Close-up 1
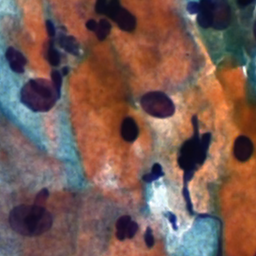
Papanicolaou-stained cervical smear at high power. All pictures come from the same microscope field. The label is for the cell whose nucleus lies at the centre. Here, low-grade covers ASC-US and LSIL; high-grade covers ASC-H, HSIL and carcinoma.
Interpretation: negative (NILM).
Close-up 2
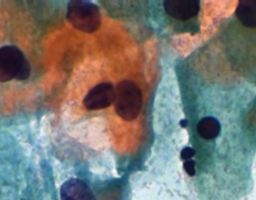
Interpretation: negative (NILM).
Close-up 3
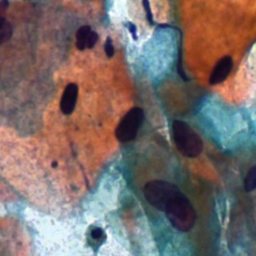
Negative (NILM).
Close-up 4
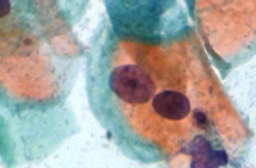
Classified as negative (NILM).
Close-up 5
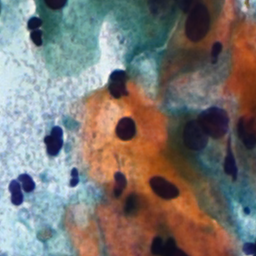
Classified as negative (NILM).
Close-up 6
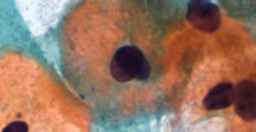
Negative (NILM).